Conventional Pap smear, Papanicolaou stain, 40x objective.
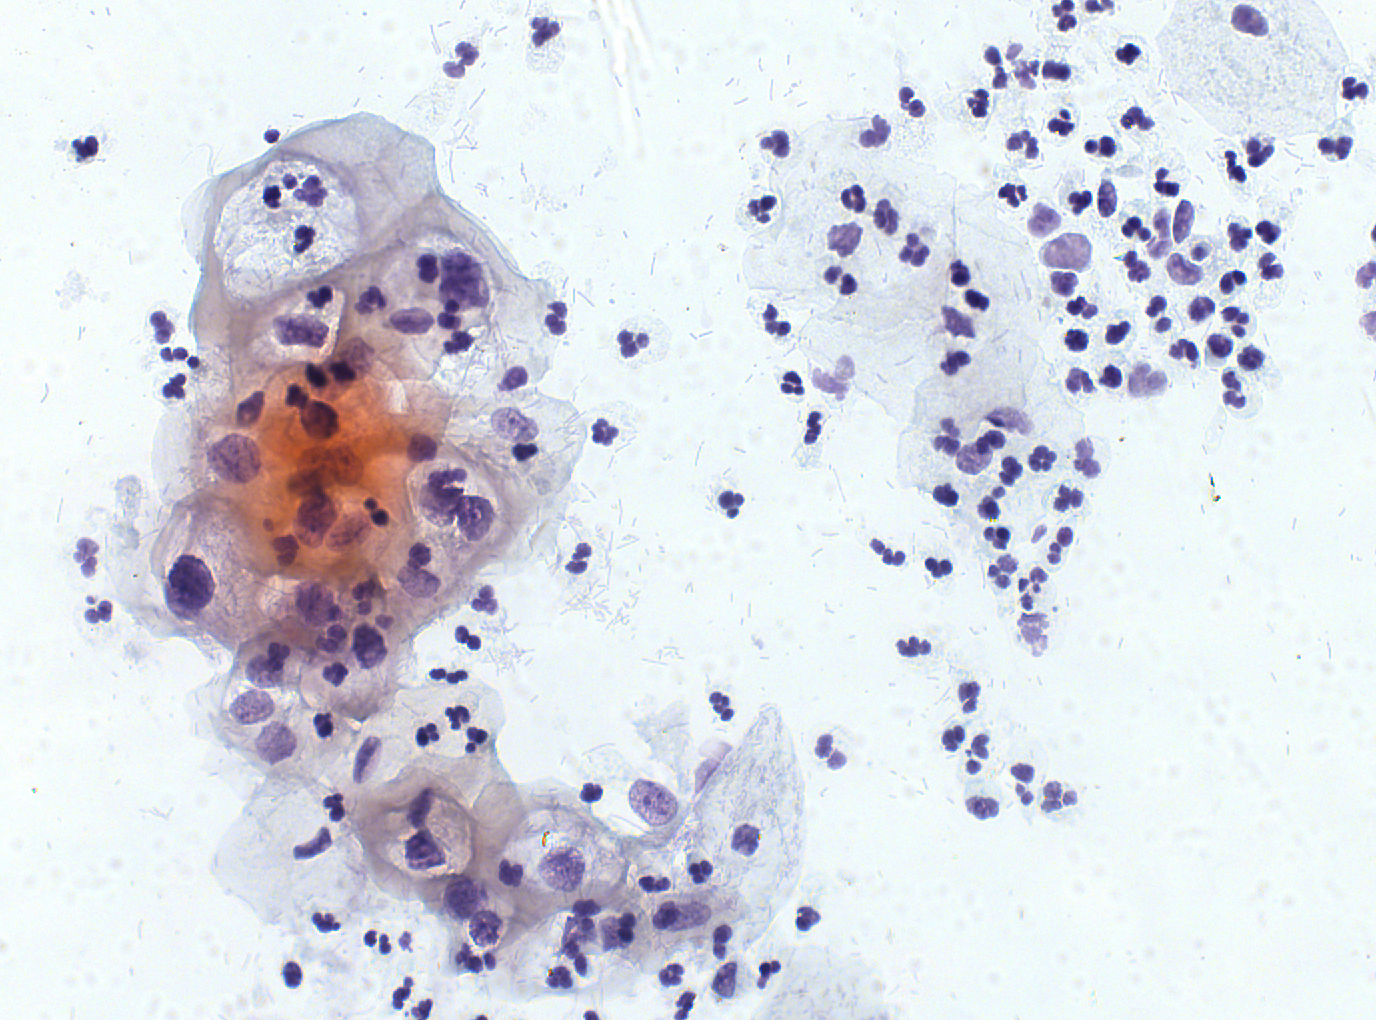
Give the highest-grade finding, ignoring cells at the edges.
Atypical or low-grade squamous change (ASC-US or LSIL).
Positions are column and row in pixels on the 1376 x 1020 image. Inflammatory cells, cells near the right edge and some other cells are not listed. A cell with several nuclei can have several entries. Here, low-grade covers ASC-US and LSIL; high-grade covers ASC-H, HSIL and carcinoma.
Low-grade range, ASC-US to LSIL: column 419, row 319; column 300, row 327; column 326, row 418; column 239, row 448; column 436, row 500; column 478, row 516; column 318, row 517; column 421, row 579; column 184, row 583; column 310, row 600; column 369, row 643; column 251, row 707; column 272, row 734; column 660, row 803; column 430, row 848; column 567, row 858; column 471, row 893; column 693, row 915; column 483, row 919
NILM: column 1248, row 20; column 844, row 238; column 959, row 327; column 512, row 426; column 976, row 458; column 369, row 758; column 422, row 805; column 310, row 841; column 744, row 842
Listed nuclei by grade: 19 low-grade and 9 NILM.